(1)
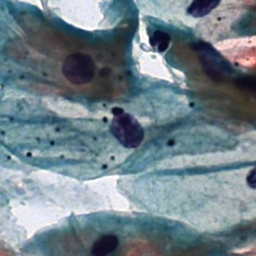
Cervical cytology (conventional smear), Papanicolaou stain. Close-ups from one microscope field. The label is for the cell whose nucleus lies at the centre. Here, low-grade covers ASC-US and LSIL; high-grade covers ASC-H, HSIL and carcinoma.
Seen here: NILM.
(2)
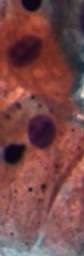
Interpretation: NILM.
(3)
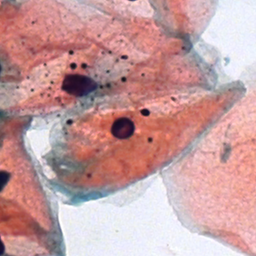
Seen here: NILM.
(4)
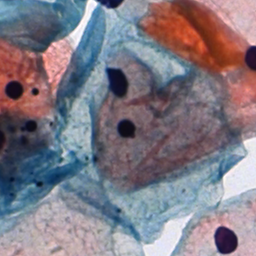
NILM.
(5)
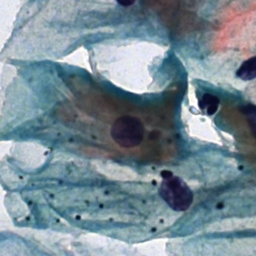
Interpretation: NILM.